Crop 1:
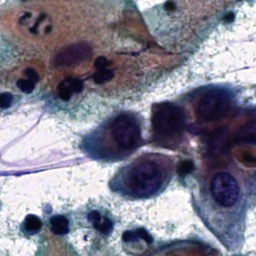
Papanicolaou-stained cervical smear at high power.
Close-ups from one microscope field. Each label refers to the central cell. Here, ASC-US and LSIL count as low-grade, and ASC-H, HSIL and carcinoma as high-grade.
Classified as high-grade squamous abnormality (ASC-H, HSIL or carcinoma).
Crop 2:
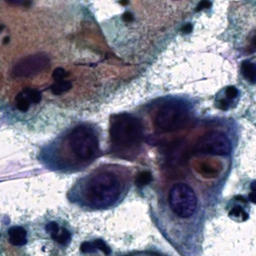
Interpretation: high-grade squamous abnormality (ASC-H, HSIL or carcinoma).
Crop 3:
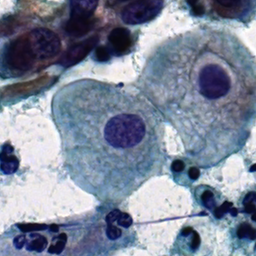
Low-grade range, ASC-US to LSIL.
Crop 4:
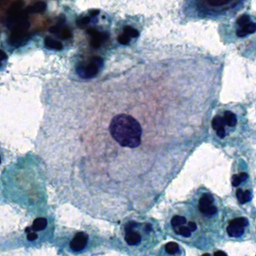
Classified as low-grade range, ASC-US to LSIL.
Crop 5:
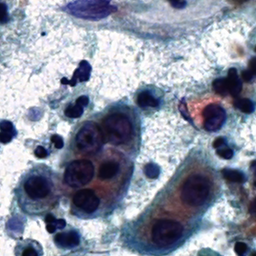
Interpretation: high-grade squamous abnormality (ASC-H, HSIL or carcinoma).
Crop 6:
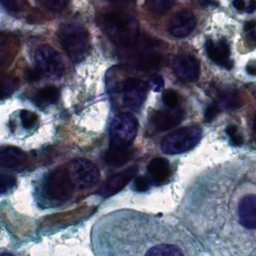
Classified as high-grade squamous abnormality (ASC-H, HSIL or carcinoma).
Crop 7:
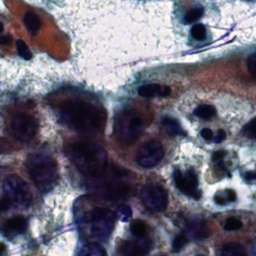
Read as high-grade squamous abnormality (ASC-H, HSIL or carcinoma).
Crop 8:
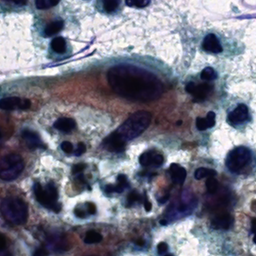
Interpretation: high-grade squamous abnormality (ASC-H, HSIL or carcinoma).